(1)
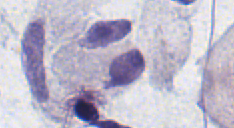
Papanicolaou-stained cervical smear at high power.
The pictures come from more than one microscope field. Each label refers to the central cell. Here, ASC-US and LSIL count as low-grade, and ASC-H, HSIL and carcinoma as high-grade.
{"grade": "NILM"}
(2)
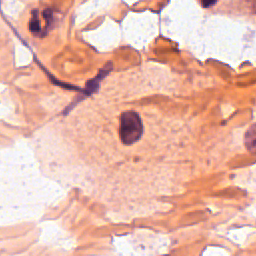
{"grade": "NILM"}
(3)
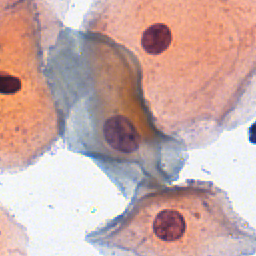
{"grade": "NILM"}